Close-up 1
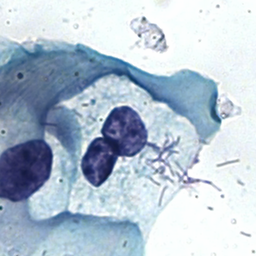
Cervical cytology (conventional smear), Papanicolaou stain.
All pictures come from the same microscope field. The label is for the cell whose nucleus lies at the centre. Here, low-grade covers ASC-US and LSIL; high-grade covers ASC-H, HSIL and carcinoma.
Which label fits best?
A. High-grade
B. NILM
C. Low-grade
C. Low-grade
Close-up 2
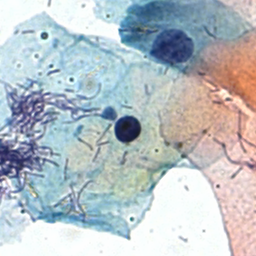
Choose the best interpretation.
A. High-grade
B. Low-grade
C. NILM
C. NILM